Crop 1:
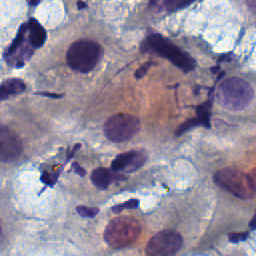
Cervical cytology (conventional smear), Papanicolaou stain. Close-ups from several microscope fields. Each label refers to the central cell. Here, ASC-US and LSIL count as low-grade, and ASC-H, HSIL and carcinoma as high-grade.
Seen here: NILM.
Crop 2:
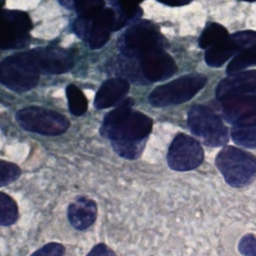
Seen here: high-grade range, ASC-H to squamous cell carcinoma.
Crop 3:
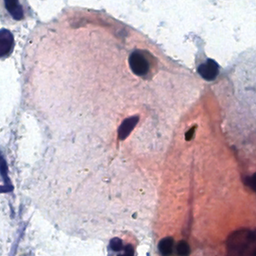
Read as NILM.
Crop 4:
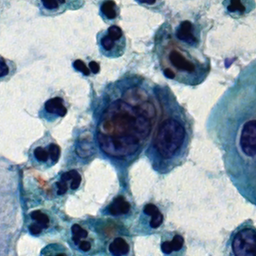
Interpretation: high-grade range, ASC-H to squamous cell carcinoma.
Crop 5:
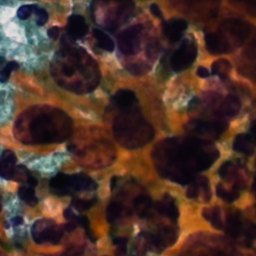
Classified as high-grade range, ASC-H to squamous cell carcinoma.